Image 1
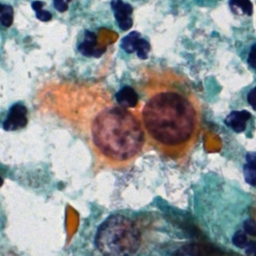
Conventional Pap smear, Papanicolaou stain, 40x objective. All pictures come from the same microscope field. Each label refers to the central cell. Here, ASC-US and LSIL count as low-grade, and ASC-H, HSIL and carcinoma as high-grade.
Interpretation: high-grade squamous abnormality (ASC-H, HSIL or carcinoma).
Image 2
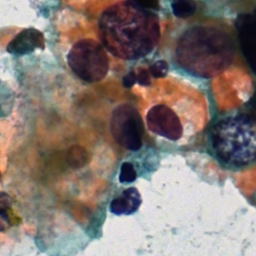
Classified as high-grade squamous abnormality (ASC-H, HSIL or carcinoma).
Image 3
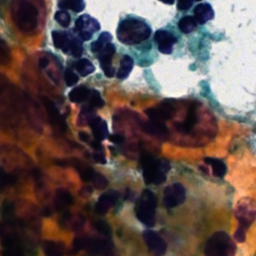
Read as high-grade squamous abnormality (ASC-H, HSIL or carcinoma).